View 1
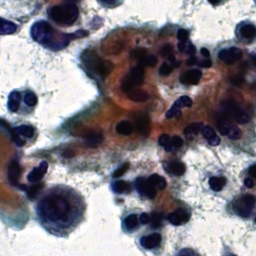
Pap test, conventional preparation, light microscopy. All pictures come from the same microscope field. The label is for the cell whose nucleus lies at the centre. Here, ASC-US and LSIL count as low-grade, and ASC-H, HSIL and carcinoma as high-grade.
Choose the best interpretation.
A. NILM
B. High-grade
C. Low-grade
C. Low-grade
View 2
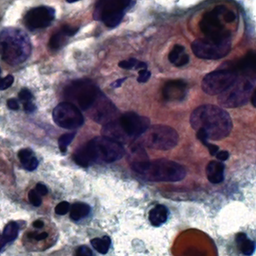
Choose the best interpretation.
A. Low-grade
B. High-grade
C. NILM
B. High-grade